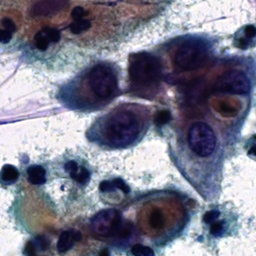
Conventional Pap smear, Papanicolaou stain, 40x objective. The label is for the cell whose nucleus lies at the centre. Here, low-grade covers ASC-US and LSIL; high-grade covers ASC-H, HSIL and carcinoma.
Grade: high-grade range, ASC-H to squamous cell carcinoma